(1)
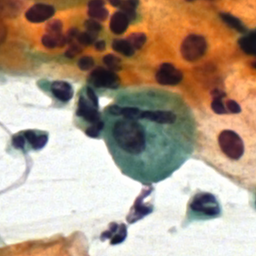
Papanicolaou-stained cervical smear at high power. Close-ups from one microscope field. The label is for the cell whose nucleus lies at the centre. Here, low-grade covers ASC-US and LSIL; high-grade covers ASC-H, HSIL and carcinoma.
Interpretation: NILM.
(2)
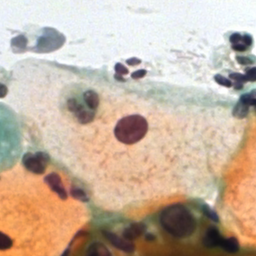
Seen here: NILM.
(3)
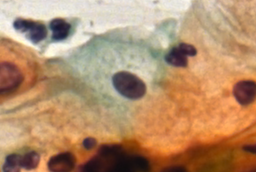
Seen here: NILM.
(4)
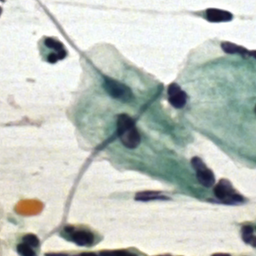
Read as NILM.
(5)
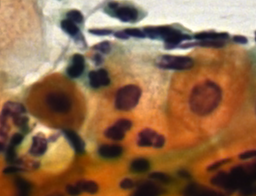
Interpretation: NILM.
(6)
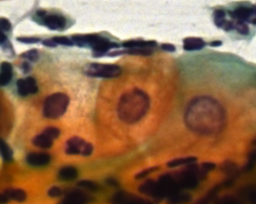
Classified as NILM.